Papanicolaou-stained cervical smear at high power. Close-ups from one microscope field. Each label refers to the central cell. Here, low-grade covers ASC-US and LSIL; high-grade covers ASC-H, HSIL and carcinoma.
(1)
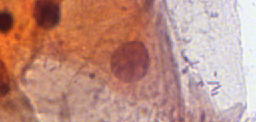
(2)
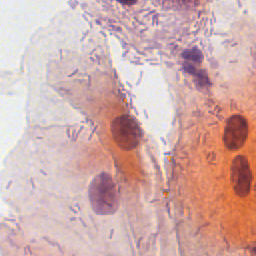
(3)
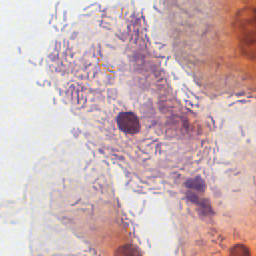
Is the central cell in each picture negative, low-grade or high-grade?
Image 1: negative for intraepithelial lesion or malignancy (NILM)
Image 2: negative for intraepithelial lesion or malignancy (NILM)
Image 3: negative for intraepithelial lesion or malignancy (NILM)